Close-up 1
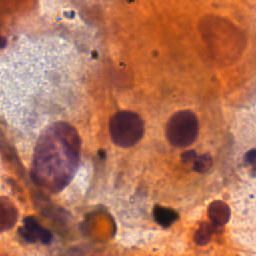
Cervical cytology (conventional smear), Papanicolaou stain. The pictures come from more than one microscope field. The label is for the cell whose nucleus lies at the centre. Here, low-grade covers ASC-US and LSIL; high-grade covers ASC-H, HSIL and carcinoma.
Negative (NILM).
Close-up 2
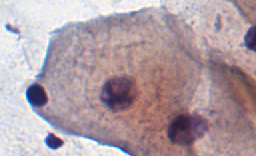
Negative (NILM).
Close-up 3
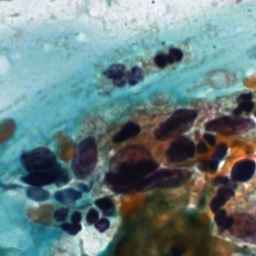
Read as high-grade (ASC-H or worse).
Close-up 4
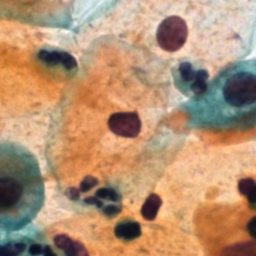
Negative (NILM).